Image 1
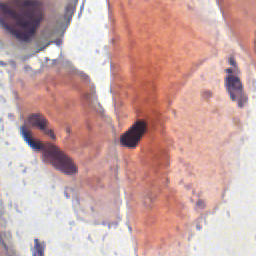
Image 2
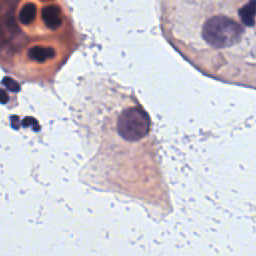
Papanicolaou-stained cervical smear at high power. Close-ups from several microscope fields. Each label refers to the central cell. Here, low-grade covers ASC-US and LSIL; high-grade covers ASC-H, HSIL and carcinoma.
Image 1: negative for intraepithelial lesion or malignancy (NILM)
Image 2: negative for intraepithelial lesion or malignancy (NILM)